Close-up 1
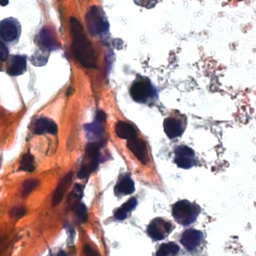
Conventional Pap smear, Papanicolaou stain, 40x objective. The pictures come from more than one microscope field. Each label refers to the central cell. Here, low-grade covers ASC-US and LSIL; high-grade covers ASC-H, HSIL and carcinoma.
Interpretation: high-grade squamous abnormality (ASC-H, HSIL or carcinoma).
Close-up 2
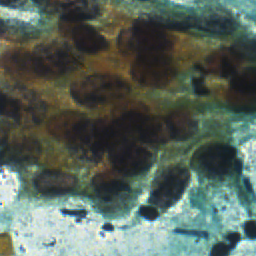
High-grade squamous abnormality (ASC-H, HSIL or carcinoma).
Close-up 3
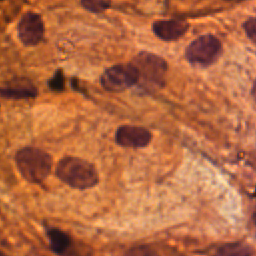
Negative for intraepithelial lesion or malignancy (NILM).